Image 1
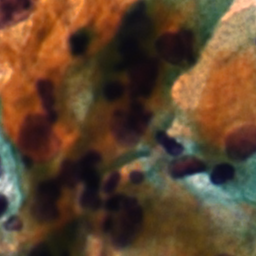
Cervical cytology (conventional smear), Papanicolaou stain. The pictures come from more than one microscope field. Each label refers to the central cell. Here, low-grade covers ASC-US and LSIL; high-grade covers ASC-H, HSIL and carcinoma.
Classified as negative (NILM).
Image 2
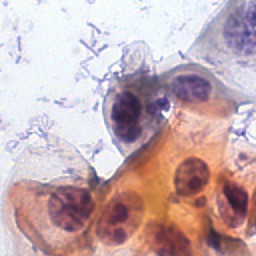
Classified as low-grade (ASC-US or LSIL).
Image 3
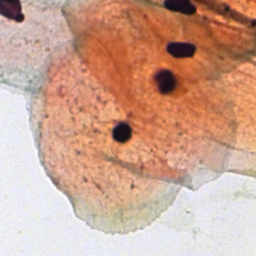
Classified as negative (NILM).